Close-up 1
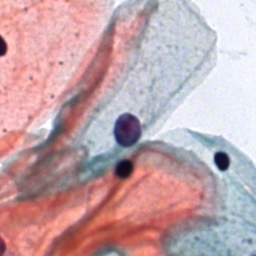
Cervical cytology (conventional smear), Papanicolaou stain.
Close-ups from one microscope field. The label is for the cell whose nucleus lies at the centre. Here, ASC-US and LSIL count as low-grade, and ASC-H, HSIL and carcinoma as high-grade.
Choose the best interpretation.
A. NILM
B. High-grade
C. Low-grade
A. NILM
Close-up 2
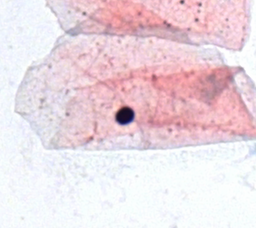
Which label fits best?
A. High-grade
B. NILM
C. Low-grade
B. NILM
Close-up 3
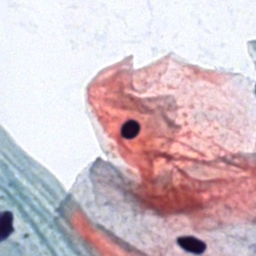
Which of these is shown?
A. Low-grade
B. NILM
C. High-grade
B. NILM